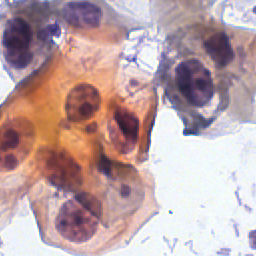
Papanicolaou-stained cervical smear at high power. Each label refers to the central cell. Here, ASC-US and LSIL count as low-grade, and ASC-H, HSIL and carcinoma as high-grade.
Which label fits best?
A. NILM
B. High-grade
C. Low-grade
C. Low-grade